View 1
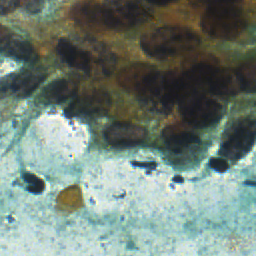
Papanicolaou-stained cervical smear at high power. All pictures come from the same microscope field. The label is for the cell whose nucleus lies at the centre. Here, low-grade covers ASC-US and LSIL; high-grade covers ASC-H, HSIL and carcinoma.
Read as high-grade squamous abnormality (ASC-H, HSIL or carcinoma).
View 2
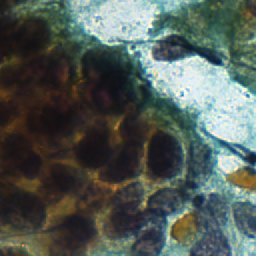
Interpretation: high-grade squamous abnormality (ASC-H, HSIL or carcinoma).
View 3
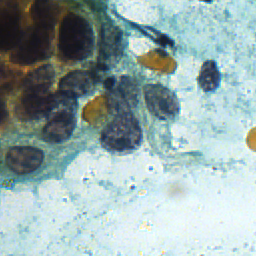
High-grade squamous abnormality (ASC-H, HSIL or carcinoma).
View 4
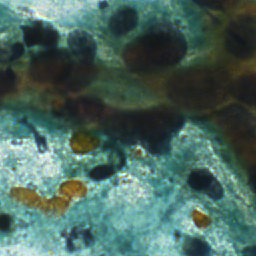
Seen here: high-grade squamous abnormality (ASC-H, HSIL or carcinoma).
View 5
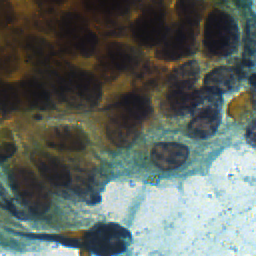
Interpretation: high-grade squamous abnormality (ASC-H, HSIL or carcinoma).